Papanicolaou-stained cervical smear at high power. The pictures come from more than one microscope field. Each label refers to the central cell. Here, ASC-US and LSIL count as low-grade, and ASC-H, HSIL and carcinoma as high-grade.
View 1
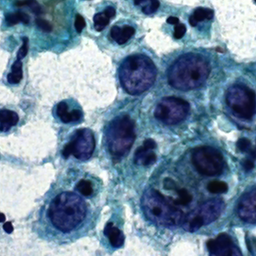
Grade: high-grade range, ASC-H to squamous cell carcinoma
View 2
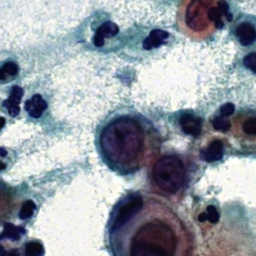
Grade: high-grade range, ASC-H to squamous cell carcinoma
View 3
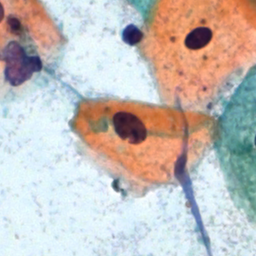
Grade: negative for intraepithelial lesion or malignancy (NILM)
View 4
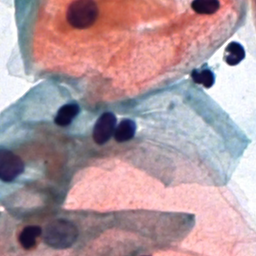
Grade: negative for intraepithelial lesion or malignancy (NILM)
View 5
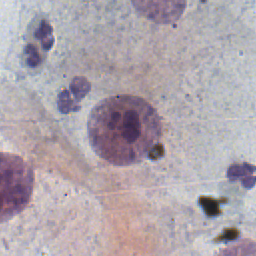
Grade: low-grade (ASC-US or LSIL)
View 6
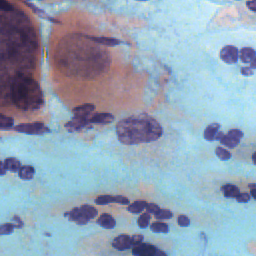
Grade: negative for intraepithelial lesion or malignancy (NILM)
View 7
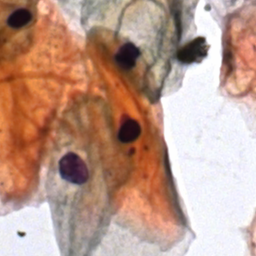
Grade: negative for intraepithelial lesion or malignancy (NILM)
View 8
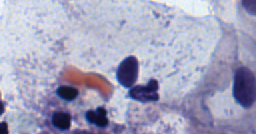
Grade: negative for intraepithelial lesion or malignancy (NILM)